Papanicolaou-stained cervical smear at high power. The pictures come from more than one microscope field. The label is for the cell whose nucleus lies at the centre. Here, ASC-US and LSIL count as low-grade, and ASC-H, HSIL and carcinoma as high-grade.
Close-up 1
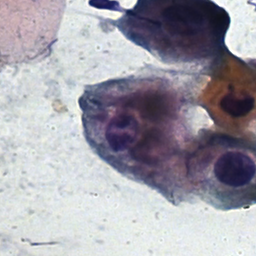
{"grade": "low-grade"}
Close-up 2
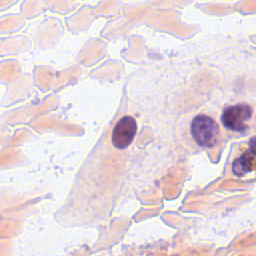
{"grade": "NILM"}
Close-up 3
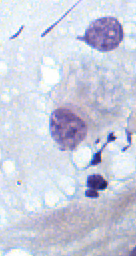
{"grade": "NILM"}
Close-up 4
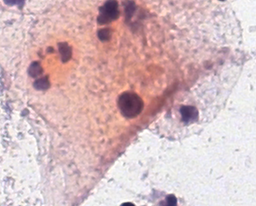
{"grade": "NILM"}
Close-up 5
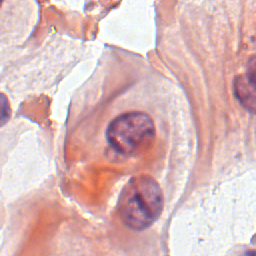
{"grade": "low-grade"}
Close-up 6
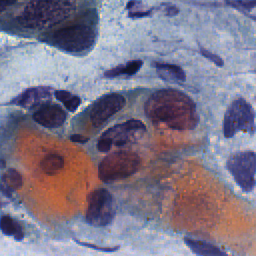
{"grade": "high-grade"}
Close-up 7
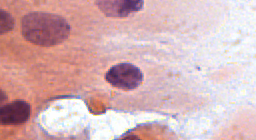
{"grade": "NILM"}
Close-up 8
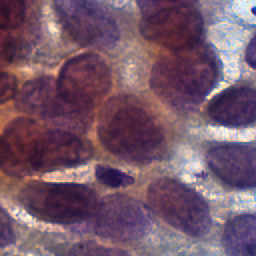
{"grade": "high-grade"}